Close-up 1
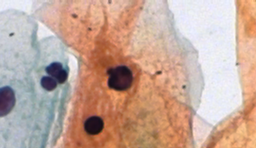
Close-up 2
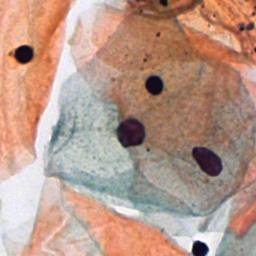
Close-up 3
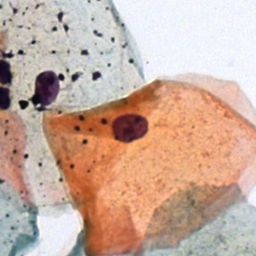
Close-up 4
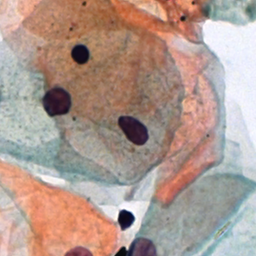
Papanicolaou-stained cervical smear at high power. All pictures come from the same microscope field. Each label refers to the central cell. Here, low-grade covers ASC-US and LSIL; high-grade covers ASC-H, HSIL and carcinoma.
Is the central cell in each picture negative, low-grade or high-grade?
Close-up 1: negative for intraepithelial lesion or malignancy (NILM)
Close-up 2: negative for intraepithelial lesion or malignancy (NILM)
Close-up 3: negative for intraepithelial lesion or malignancy (NILM)
Close-up 4: negative for intraepithelial lesion or malignancy (NILM)